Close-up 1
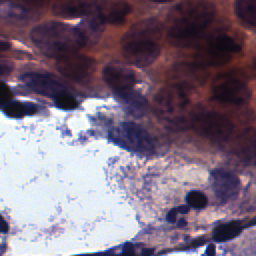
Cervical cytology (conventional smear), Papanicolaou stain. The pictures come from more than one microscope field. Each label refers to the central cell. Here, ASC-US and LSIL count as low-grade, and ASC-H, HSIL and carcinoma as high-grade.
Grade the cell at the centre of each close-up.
Classified as high-grade.
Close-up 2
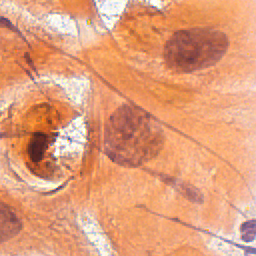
Low-grade range, ASC-US to LSIL.
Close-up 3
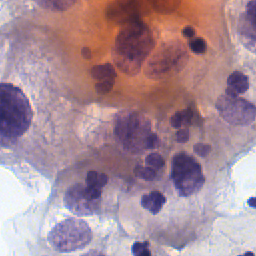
Classified as low-grade range, ASC-US to LSIL.
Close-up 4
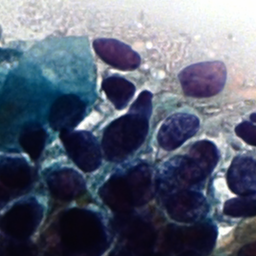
Seen here: high-grade.
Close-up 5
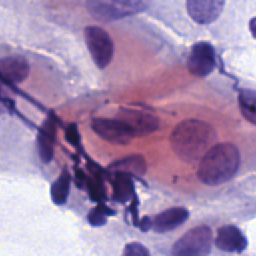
Classified as negative for intraepithelial lesion or malignancy (NILM).
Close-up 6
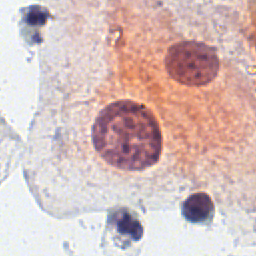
Read as low-grade range, ASC-US to LSIL.